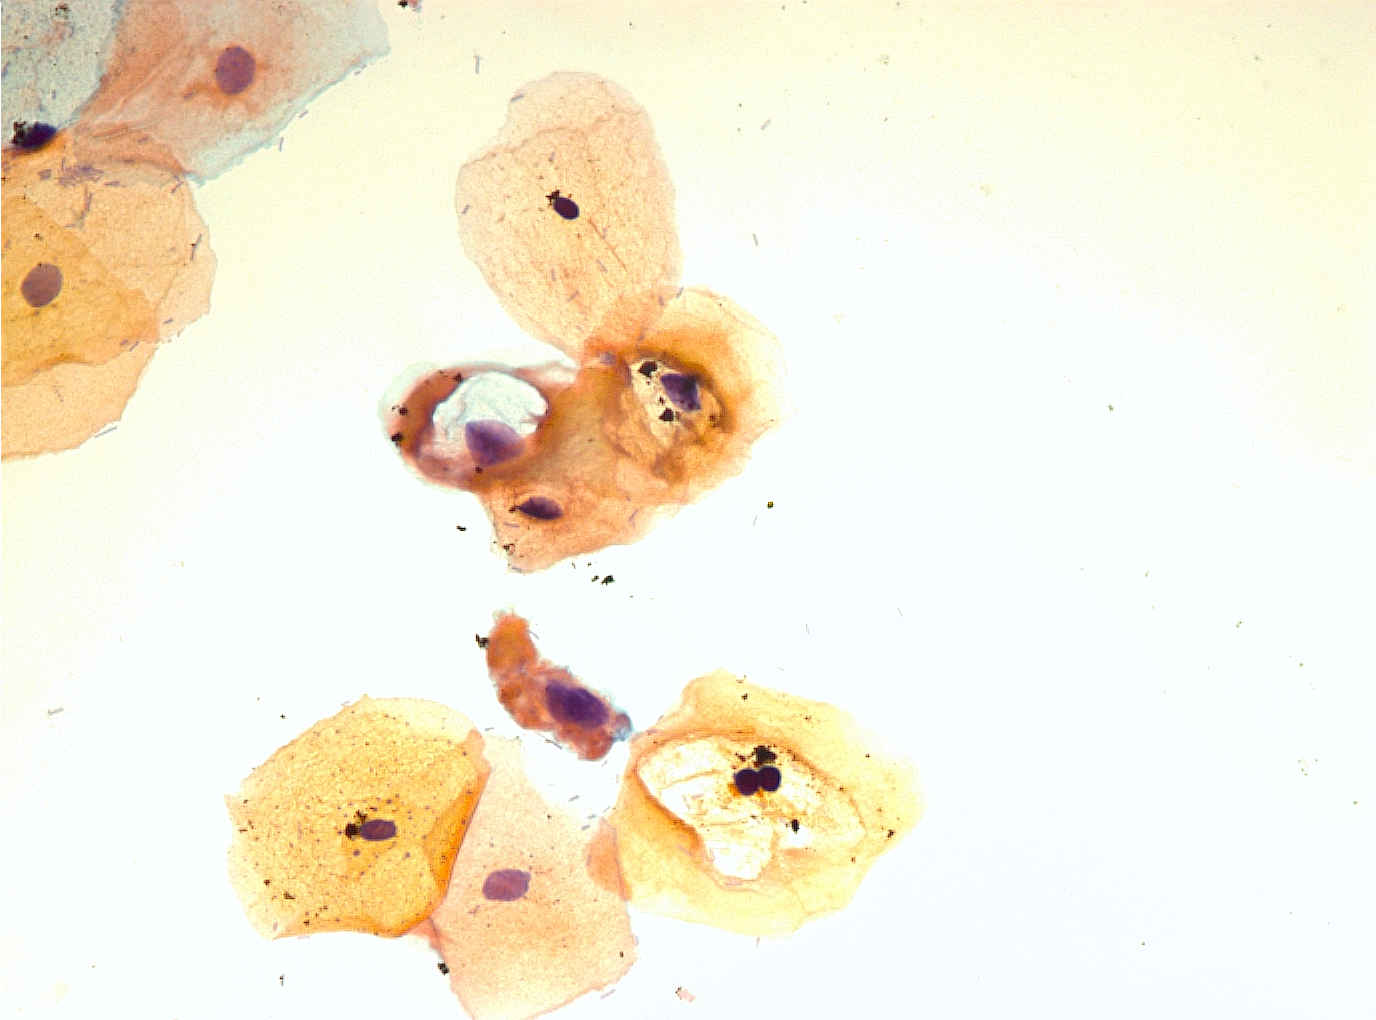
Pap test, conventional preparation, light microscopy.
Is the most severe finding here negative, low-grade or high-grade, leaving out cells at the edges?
Low-grade (ASC-US or LSIL).
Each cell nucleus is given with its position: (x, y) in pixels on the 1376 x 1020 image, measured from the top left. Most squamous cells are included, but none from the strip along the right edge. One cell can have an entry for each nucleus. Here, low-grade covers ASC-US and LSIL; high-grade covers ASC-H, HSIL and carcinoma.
Atypical or low-grade squamous change (ASC-US or LSIL): (687, 389); (496, 443); (564, 703); (593, 709); (771, 780); (748, 781)
Negative for intraepithelial lesion or malignancy (NILM): (238, 71); (563, 214); (43, 283); (542, 505); (376, 828); (514, 882)
Listed nuclei by grade: 6 NILM and 6 low-grade.